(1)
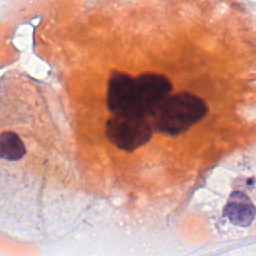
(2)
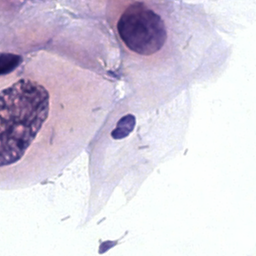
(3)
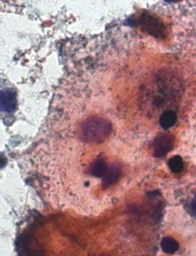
Cervical cytology (conventional smear), Papanicolaou stain.
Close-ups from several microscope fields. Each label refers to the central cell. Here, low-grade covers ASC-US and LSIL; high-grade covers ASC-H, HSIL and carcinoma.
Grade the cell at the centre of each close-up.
Image 1: low-grade
Image 2: negative (NILM)
Image 3: negative (NILM)